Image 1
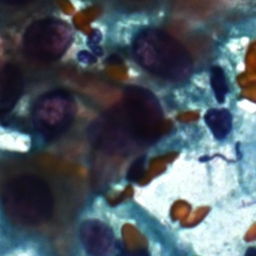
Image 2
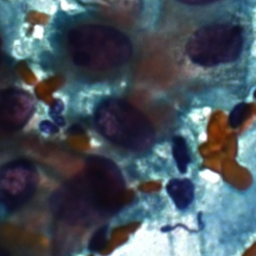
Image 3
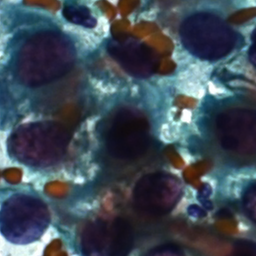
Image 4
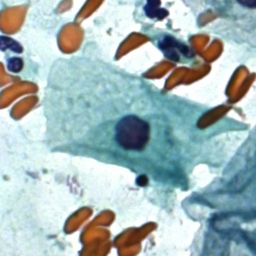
Conventional Pap smear, Papanicolaou stain, 40x objective.
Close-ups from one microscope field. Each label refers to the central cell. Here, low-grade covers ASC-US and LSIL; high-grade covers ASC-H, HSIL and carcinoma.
Image 1: high-grade squamous abnormality (ASC-H, HSIL or carcinoma)
Image 2: high-grade squamous abnormality (ASC-H, HSIL or carcinoma)
Image 3: high-grade squamous abnormality (ASC-H, HSIL or carcinoma)
Image 4: negative (NILM)